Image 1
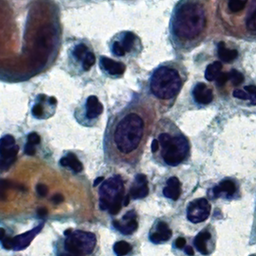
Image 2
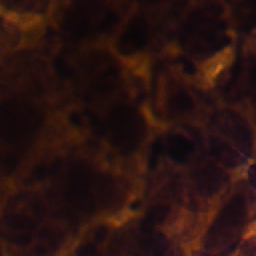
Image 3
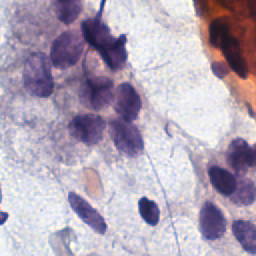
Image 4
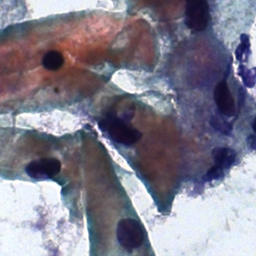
Pap test, conventional preparation, light microscopy.
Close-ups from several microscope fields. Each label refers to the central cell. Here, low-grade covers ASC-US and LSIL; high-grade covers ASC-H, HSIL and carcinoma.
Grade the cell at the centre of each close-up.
Image 1: high-grade (ASC-H or worse)
Image 2: high-grade (ASC-H or worse)
Image 3: NILM
Image 4: NILM